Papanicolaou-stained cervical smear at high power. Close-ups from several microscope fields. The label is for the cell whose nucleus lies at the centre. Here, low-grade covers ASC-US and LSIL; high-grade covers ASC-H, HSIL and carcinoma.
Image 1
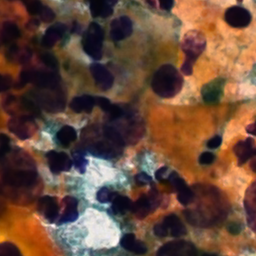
Grade: high-grade squamous abnormality (ASC-H, HSIL or carcinoma)
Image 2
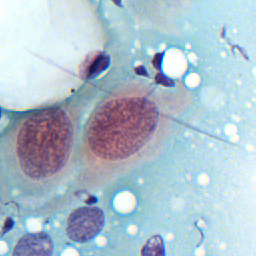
Grade: high-grade squamous abnormality (ASC-H, HSIL or carcinoma)
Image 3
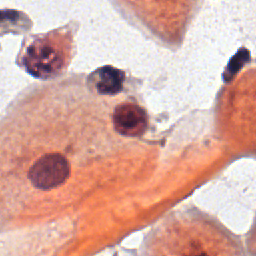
Grade: negative (NILM)
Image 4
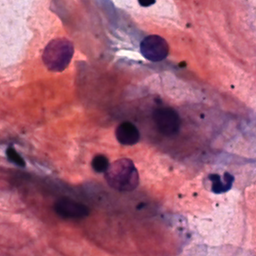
Grade: negative (NILM)
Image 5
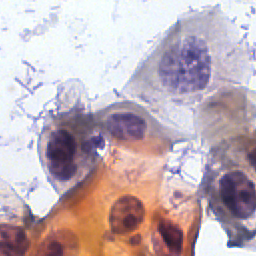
Grade: low-grade range, ASC-US to LSIL
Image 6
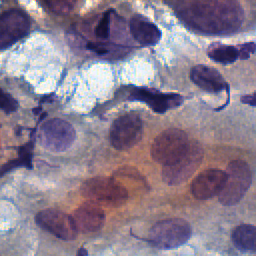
Grade: negative (NILM)